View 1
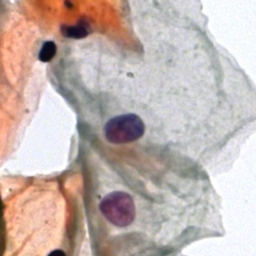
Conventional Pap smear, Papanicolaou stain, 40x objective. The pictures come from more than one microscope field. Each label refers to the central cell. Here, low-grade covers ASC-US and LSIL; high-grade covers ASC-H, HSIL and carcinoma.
Interpretation: negative (NILM).
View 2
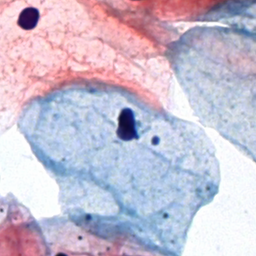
Read as negative (NILM).